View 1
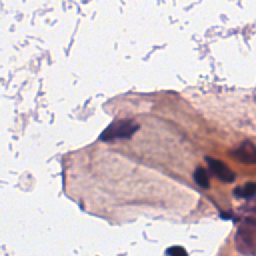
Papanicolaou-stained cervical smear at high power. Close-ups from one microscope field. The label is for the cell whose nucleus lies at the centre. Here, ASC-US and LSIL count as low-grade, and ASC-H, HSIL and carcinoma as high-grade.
NILM.
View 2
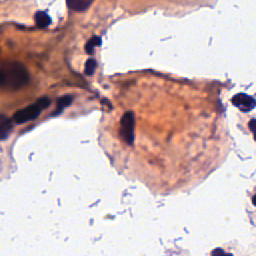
Seen here: NILM.
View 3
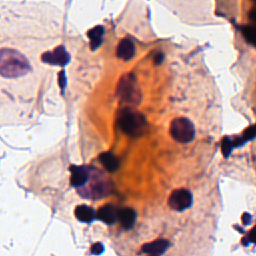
Classified as NILM.
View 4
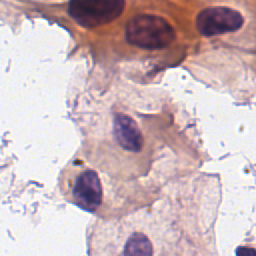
Seen here: NILM.